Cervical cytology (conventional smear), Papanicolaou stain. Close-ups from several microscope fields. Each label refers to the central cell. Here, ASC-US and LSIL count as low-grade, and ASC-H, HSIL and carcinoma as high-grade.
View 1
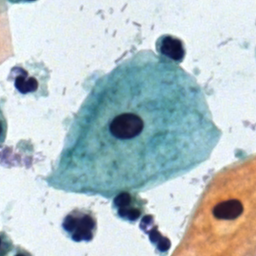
Grade: NILM
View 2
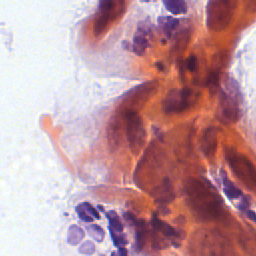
Grade: low-grade range, ASC-US to LSIL
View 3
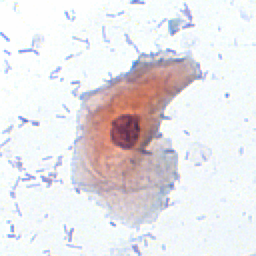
Grade: NILM